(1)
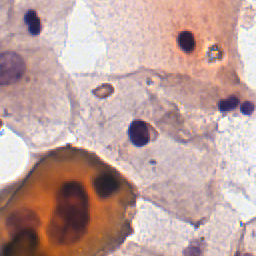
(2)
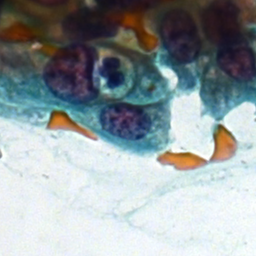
Cervical cytology (conventional smear), Papanicolaou stain.
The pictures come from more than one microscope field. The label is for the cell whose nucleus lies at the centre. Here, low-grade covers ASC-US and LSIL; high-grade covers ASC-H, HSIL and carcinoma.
Image 1: negative for intraepithelial lesion or malignancy (NILM)
Image 2: high-grade